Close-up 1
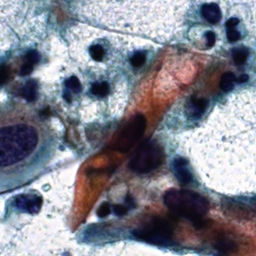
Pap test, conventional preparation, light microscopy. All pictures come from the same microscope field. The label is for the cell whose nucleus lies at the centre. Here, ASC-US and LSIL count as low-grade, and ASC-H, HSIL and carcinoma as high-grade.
Grade: high-grade range, ASC-H to squamous cell carcinoma
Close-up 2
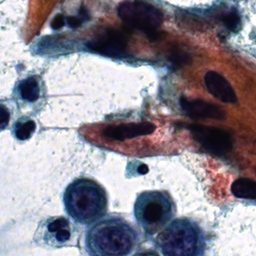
Grade: high-grade range, ASC-H to squamous cell carcinoma
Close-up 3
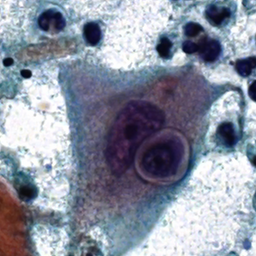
Grade: high-grade range, ASC-H to squamous cell carcinoma
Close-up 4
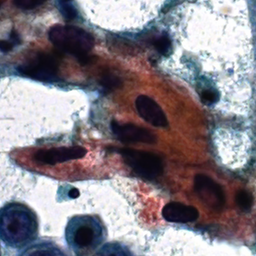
Grade: high-grade range, ASC-H to squamous cell carcinoma